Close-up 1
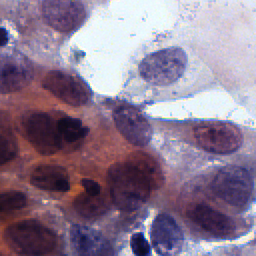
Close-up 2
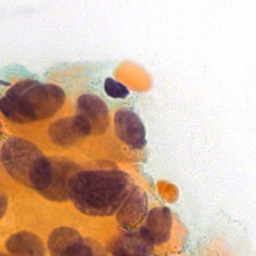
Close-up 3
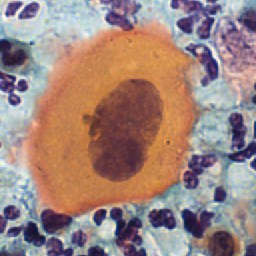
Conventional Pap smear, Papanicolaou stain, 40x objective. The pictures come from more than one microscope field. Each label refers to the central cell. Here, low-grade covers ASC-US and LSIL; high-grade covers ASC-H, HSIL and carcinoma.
Close-up 1: high-grade range, ASC-H to squamous cell carcinoma
Close-up 2: high-grade range, ASC-H to squamous cell carcinoma
Close-up 3: low-grade (ASC-US or LSIL)